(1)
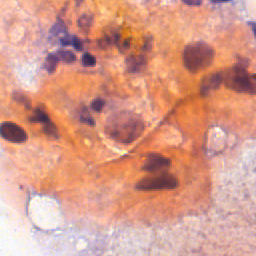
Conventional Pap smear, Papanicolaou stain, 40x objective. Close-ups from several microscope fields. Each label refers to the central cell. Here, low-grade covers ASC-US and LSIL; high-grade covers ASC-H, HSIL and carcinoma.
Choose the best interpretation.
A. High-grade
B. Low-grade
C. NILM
C. NILM
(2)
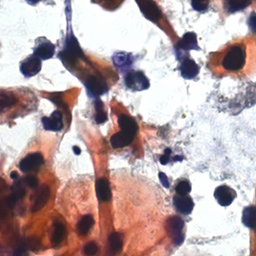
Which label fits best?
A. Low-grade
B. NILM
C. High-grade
C. High-grade
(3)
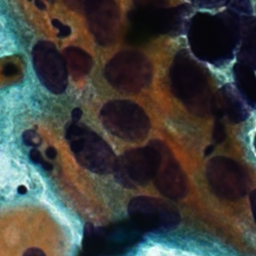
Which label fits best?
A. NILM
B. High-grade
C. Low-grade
B. High-grade